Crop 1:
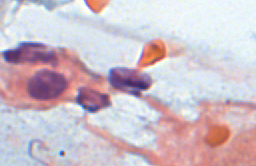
Pap test, conventional preparation, light microscopy.
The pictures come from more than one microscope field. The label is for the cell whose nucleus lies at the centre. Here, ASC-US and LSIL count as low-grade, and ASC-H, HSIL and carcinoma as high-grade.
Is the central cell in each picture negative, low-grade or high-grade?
Classified as NILM.
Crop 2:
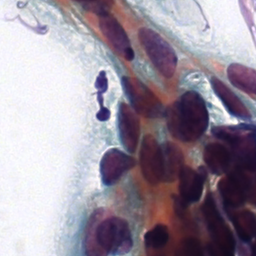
High-grade.
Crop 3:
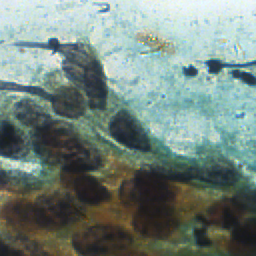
Seen here: high-grade.
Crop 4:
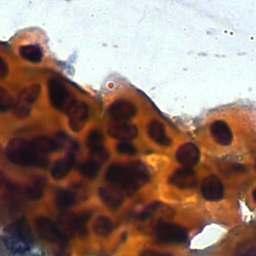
Low-grade.
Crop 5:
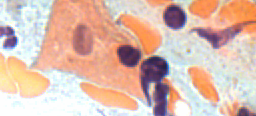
Classified as NILM.
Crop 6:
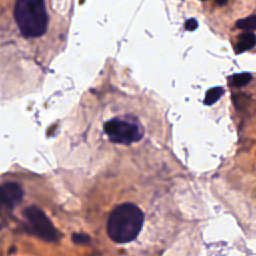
Read as low-grade.
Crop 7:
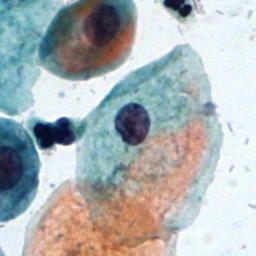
Interpretation: NILM.
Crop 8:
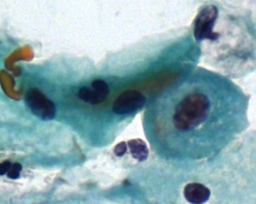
Seen here: NILM.